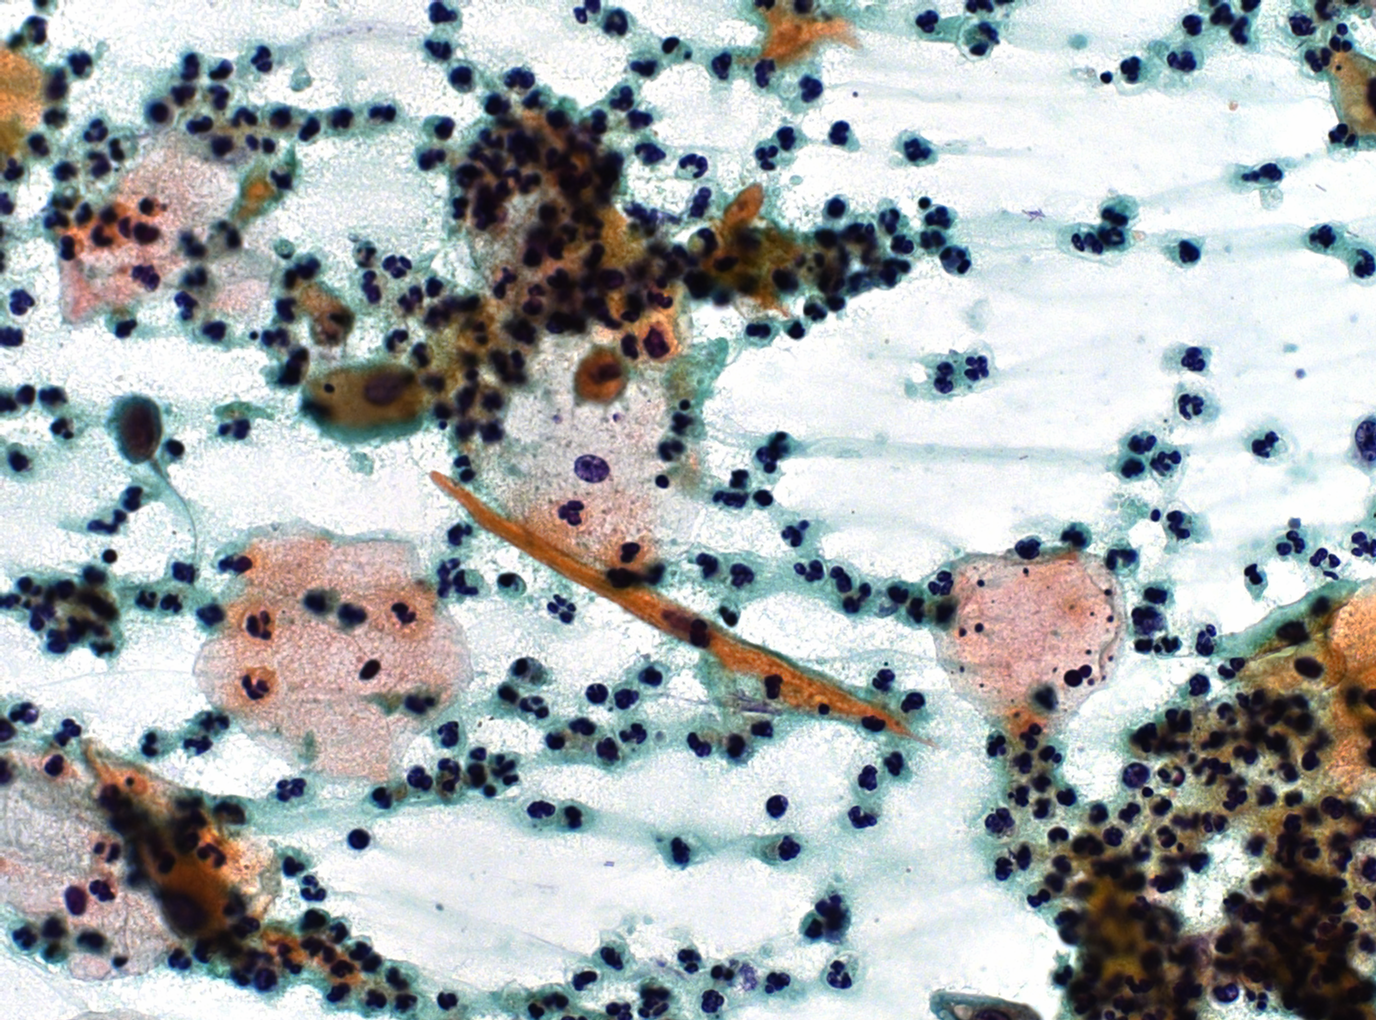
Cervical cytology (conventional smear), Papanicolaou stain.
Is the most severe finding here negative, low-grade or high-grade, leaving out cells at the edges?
High-grade range, ASC-H to squamous cell carcinoma.
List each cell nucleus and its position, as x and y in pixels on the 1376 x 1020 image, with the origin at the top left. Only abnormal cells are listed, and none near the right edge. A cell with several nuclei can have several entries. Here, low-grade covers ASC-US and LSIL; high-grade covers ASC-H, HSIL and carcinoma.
High-grade (ASC-H or worse): x=139, y=428; x=679, y=622